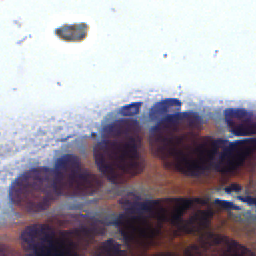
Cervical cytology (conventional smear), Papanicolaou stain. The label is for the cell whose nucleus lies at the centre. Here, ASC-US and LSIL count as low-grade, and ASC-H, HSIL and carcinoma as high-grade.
{"grade": "high-grade"}